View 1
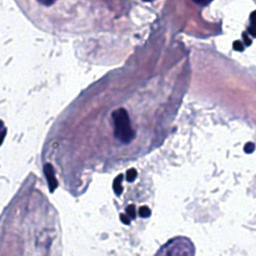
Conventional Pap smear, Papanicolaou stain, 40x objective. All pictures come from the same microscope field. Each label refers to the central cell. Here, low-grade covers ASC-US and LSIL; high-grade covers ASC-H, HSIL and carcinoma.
{"grade": "NILM"}
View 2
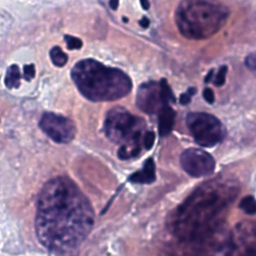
{"grade": "low-grade"}
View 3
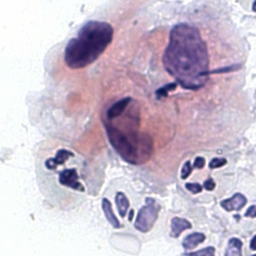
{"grade": "low-grade"}